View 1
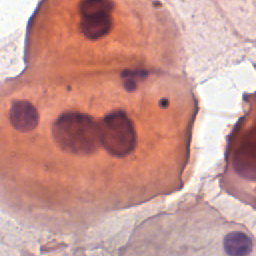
Cervical cytology (conventional smear), Papanicolaou stain.
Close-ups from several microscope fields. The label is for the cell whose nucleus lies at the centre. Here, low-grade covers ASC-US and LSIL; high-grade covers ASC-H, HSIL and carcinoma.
Read as low-grade range, ASC-US to LSIL.
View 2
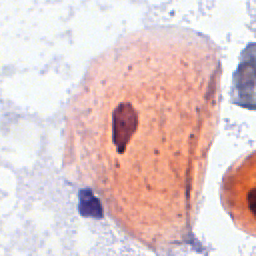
Interpretation: NILM.
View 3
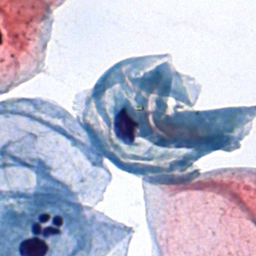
Read as NILM.